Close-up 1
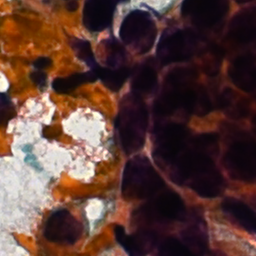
Papanicolaou-stained cervical smear at high power.
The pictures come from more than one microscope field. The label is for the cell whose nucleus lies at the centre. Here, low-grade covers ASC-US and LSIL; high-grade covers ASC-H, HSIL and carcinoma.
Grade: high-grade range, ASC-H to squamous cell carcinoma
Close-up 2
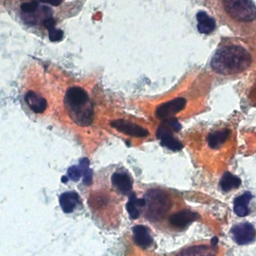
Grade: high-grade range, ASC-H to squamous cell carcinoma